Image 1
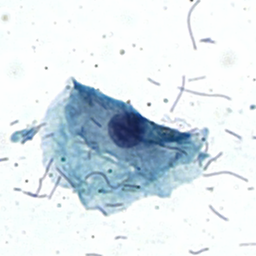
Conventional Pap smear, Papanicolaou stain, 40x objective.
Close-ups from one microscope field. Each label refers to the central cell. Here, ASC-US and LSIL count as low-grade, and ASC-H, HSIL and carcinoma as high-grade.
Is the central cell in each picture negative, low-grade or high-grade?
Read as negative for intraepithelial lesion or malignancy (NILM).
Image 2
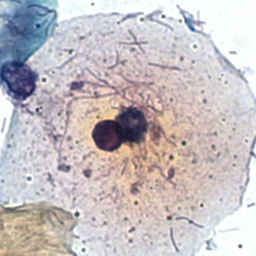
Read as negative for intraepithelial lesion or malignancy (NILM).